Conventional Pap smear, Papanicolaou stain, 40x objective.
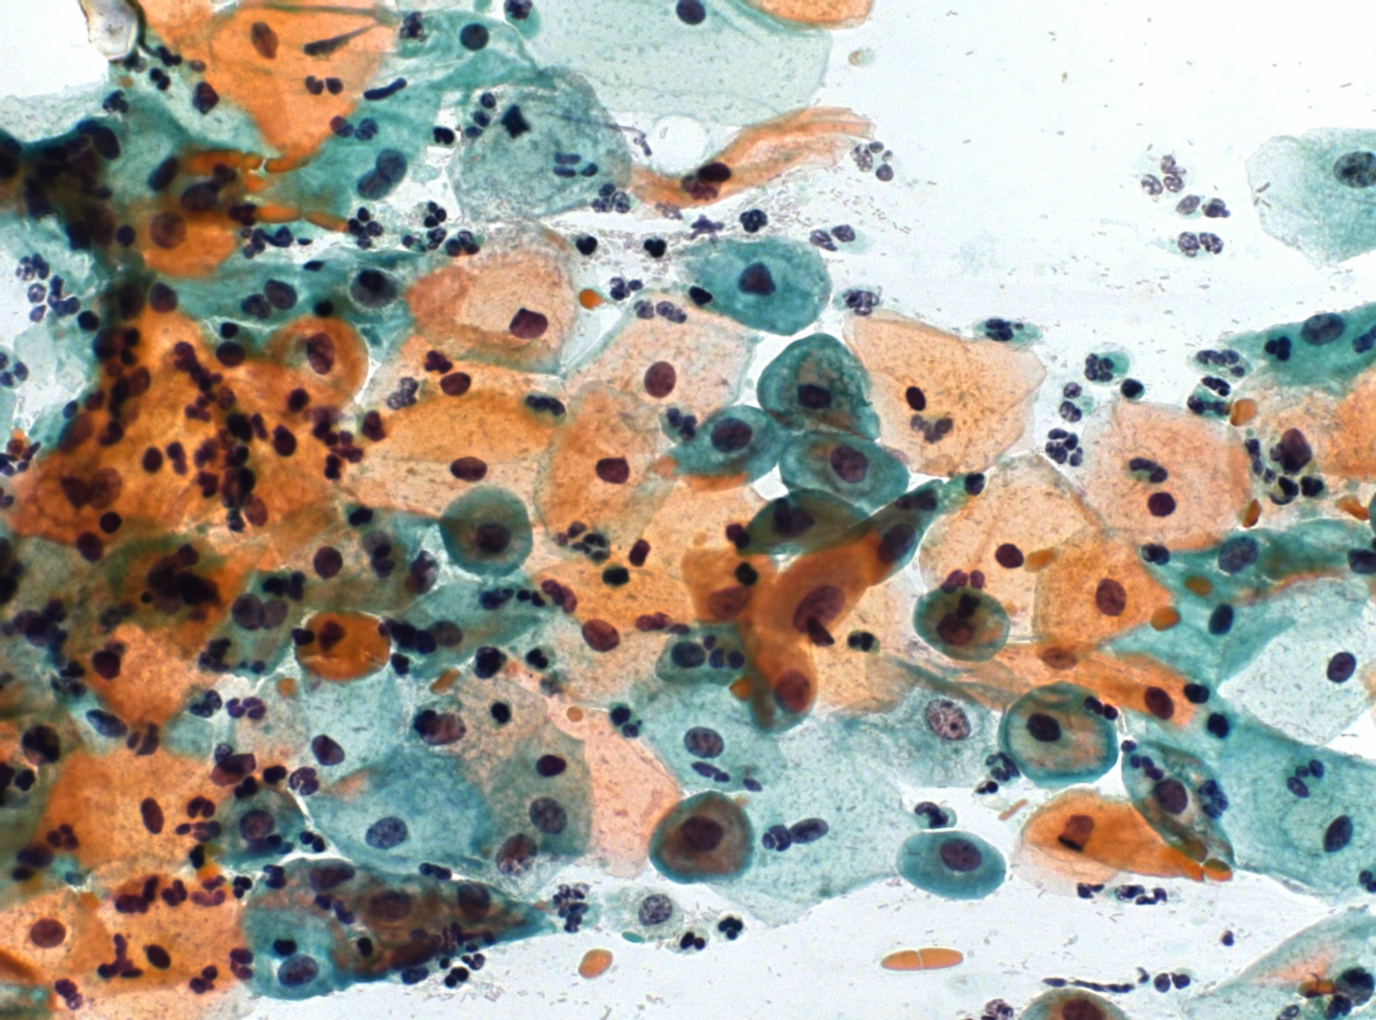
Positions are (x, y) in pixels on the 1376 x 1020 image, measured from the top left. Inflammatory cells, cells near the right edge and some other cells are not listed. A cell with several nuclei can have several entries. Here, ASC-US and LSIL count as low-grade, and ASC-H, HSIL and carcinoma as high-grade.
1. NILM: (691, 12)
2. NILM: (474, 38)
3. NILM: (260, 40)
4. NILM: (206, 97)
5. NILM: (516, 122)
6. NILM: (388, 166)
7. NILM: (716, 171)
8. NILM: (376, 180)
9. NILM: (200, 200)
10. NILM: (170, 224)
11. NILM: (761, 280)
12. NILM: (380, 290)
13. NILM: (282, 296)
14. NILM: (524, 322)
15. NILM: (316, 350)
16. NILM: (230, 352)
17. NILM: (664, 366)
18. NILM: (454, 380)
19. NILM: (816, 394)
20. NILM: (914, 396)
21. NILM: (72, 422)
22. NILM: (734, 436)
23. NILM: (850, 463)
24. NILM: (468, 464)
25. NILM: (616, 474)
26. NILM: (106, 480)
27. NILM: (1158, 500)
28. NILM: (252, 510)
29. NILM: (791, 523)
30. NILM: (492, 536)
31. NILM: (899, 543)
32. NILM: (1008, 552)
33. NILM: (1238, 553)
34. NILM: (324, 554)
35. NILM: (729, 599)
36. NILM: (1114, 600)
37. Low-grade: (820, 607)
38. NILM: (248, 610)
39. NILM: (30, 617)
40. NILM: (1216, 618)
41. NILM: (39, 629)
42. NILM: (953, 632)
43. NILM: (326, 634)
44. NILM: (446, 634)
45. NILM: (602, 634)
46. NILM: (694, 650)
47. NILM: (110, 664)
48. NILM: (792, 688)
49. NILM: (1158, 696)
50. NILM: (498, 714)
51. NILM: (1044, 718)
52. NILM: (948, 720)
53. NILM: (107, 723)
54. NILM: (442, 728)
55. NILM: (708, 734)
56. NILM: (41, 745)
57. NILM: (330, 752)
58. NILM: (546, 764)
59. NILM: (1172, 796)
60. NILM: (152, 810)
61. NILM: (550, 816)
62. NILM: (256, 822)
63. NILM: (804, 824)
64. NILM: (1078, 828)
65. NILM: (705, 830)
66. NILM: (384, 832)
67. NILM: (514, 848)
68. NILM: (960, 852)
69. NILM: (330, 876)
70. NILM: (388, 900)
71. NILM: (468, 900)
72. NILM: (660, 904)
73. NILM: (50, 932)
74. NILM: (160, 954)
75. NILM: (968, 957)
76. NILM: (300, 968)
77. NILM: (1084, 1011)
Listed nuclei by grade: 76 NILM and 1 low-grade.
Highest grade among these cells: low-grade range, ASC-US to LSIL.